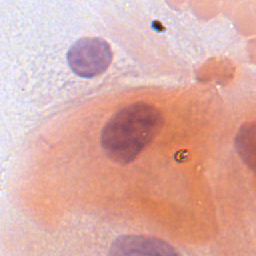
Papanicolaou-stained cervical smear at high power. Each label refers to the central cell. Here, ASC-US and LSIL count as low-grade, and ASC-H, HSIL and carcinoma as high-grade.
Seen here: atypical or low-grade squamous change (ASC-US or LSIL).